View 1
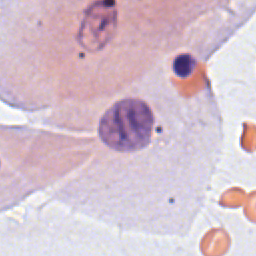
Cervical cytology (conventional smear), Papanicolaou stain.
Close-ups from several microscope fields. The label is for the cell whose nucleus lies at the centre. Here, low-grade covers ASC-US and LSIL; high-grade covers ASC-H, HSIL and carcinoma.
Classified as low-grade (ASC-US or LSIL).
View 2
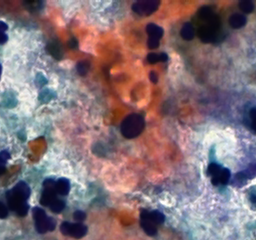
Seen here: negative for intraepithelial lesion or malignancy (NILM).
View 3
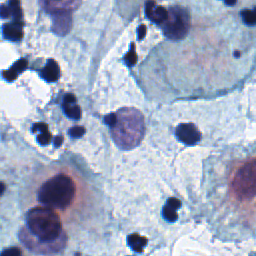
Negative for intraepithelial lesion or malignancy (NILM).
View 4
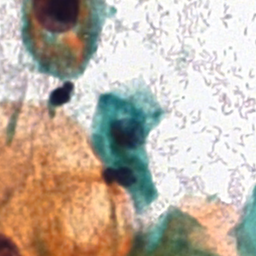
Seen here: negative for intraepithelial lesion or malignancy (NILM).
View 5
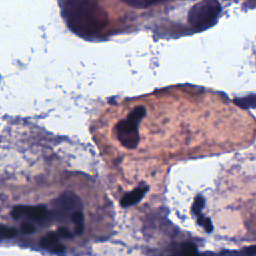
Read as negative for intraepithelial lesion or malignancy (NILM).
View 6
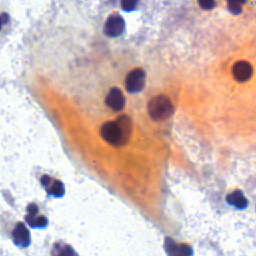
Classified as negative for intraepithelial lesion or malignancy (NILM).